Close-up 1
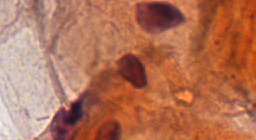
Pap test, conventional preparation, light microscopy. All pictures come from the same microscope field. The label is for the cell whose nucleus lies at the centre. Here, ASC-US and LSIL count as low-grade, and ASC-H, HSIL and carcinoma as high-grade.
Seen here: negative for intraepithelial lesion or malignancy (NILM).
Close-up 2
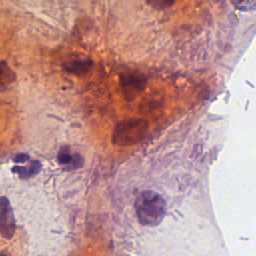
Read as negative for intraepithelial lesion or malignancy (NILM).
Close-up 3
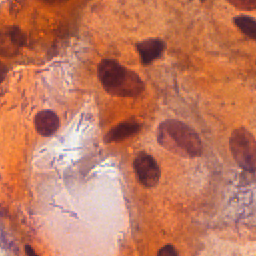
Negative for intraepithelial lesion or malignancy (NILM).
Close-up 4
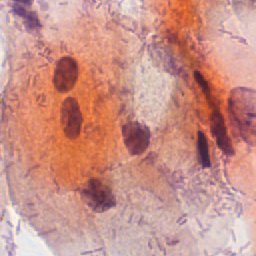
Interpretation: negative for intraepithelial lesion or malignancy (NILM).
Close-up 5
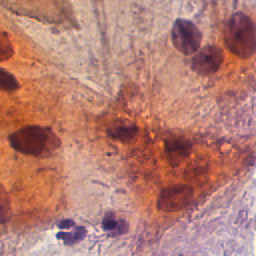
Negative for intraepithelial lesion or malignancy (NILM).